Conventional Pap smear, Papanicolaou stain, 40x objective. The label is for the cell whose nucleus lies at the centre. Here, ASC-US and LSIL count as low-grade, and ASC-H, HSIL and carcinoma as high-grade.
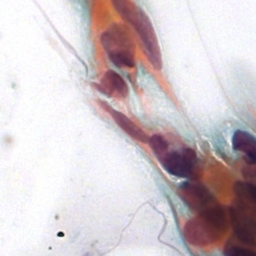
{"grade": "high-grade"}